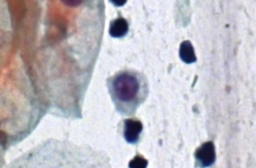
Conventional Pap smear, Papanicolaou stain, 40x objective.
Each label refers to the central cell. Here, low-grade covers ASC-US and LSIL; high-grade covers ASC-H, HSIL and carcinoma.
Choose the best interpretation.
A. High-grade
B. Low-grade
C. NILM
C. NILM